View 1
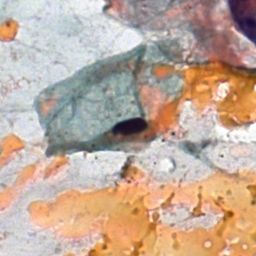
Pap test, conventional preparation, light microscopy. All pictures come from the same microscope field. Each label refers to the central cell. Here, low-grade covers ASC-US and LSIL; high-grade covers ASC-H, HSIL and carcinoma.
Interpretation: negative for intraepithelial lesion or malignancy (NILM).
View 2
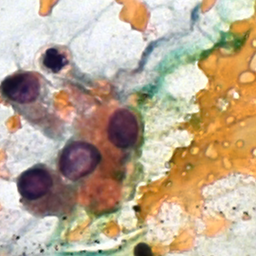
Seen here: negative for intraepithelial lesion or malignancy (NILM).
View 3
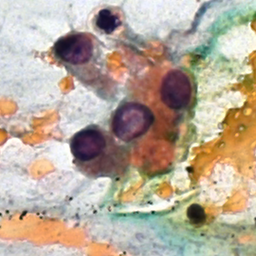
Classified as negative for intraepithelial lesion or malignancy (NILM).
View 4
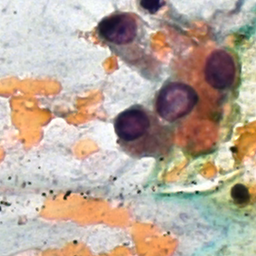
Classified as negative for intraepithelial lesion or malignancy (NILM).